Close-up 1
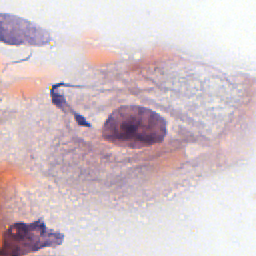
Conventional Pap smear, Papanicolaou stain, 40x objective.
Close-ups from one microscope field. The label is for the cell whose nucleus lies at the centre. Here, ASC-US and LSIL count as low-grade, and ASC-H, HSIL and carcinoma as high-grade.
{"grade": "low-grade"}
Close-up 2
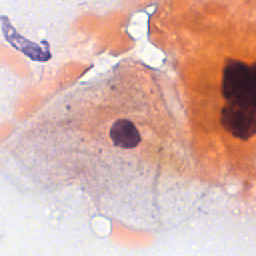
{"grade": "NILM"}
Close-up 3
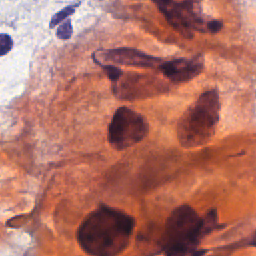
{"grade": "low-grade"}